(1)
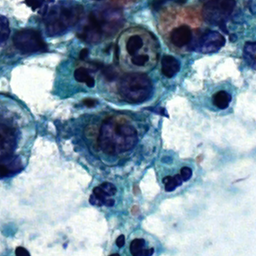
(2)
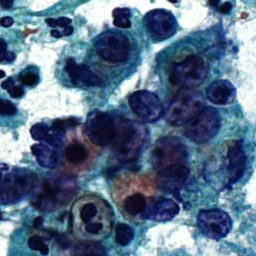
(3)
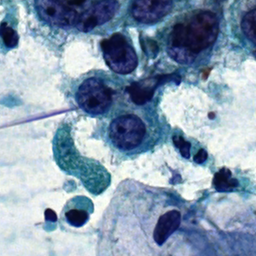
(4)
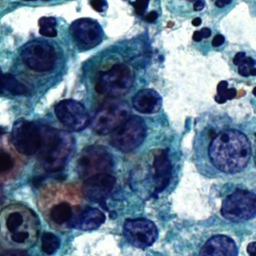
Papanicolaou-stained cervical smear at high power.
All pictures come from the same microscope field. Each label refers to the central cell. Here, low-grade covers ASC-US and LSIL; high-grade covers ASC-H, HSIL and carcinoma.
Image 1: high-grade
Image 2: high-grade
Image 3: high-grade
Image 4: high-grade